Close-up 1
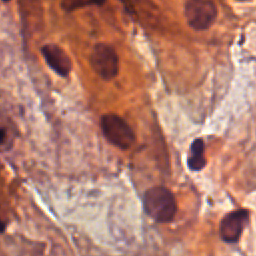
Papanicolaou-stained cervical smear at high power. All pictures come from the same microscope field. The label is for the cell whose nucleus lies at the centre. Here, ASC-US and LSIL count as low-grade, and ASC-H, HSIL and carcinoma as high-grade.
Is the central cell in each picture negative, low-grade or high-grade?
Interpretation: negative (NILM).
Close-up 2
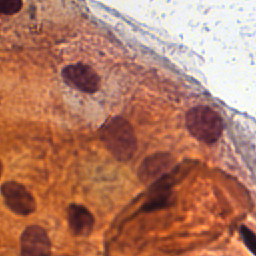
Read as negative (NILM).
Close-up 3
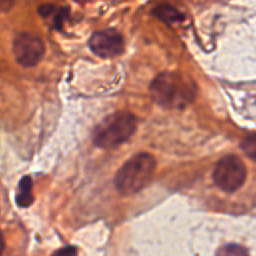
Read as negative (NILM).
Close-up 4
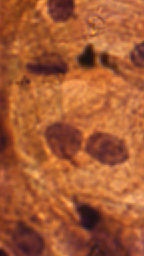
Classified as negative (NILM).
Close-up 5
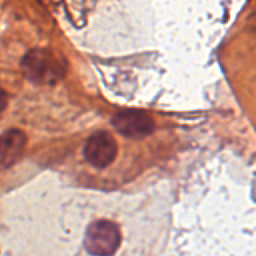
Seen here: negative (NILM).